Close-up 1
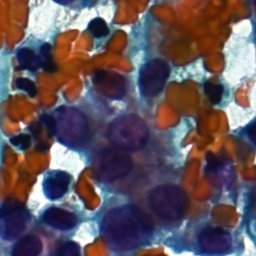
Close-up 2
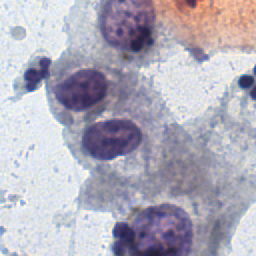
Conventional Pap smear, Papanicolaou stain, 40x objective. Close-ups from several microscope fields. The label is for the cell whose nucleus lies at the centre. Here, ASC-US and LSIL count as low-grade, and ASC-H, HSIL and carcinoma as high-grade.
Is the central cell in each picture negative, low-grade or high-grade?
Close-up 1: high-grade squamous abnormality (ASC-H, HSIL or carcinoma)
Close-up 2: low-grade range, ASC-US to LSIL